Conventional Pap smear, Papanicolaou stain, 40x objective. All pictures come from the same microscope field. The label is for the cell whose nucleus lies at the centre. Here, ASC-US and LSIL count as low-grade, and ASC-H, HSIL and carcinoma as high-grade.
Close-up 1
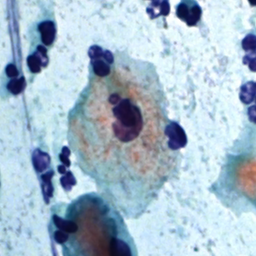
Negative for intraepithelial lesion or malignancy (NILM).
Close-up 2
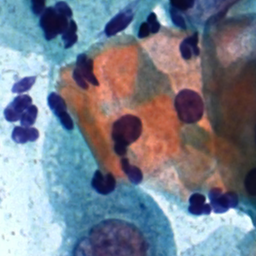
Classified as negative for intraepithelial lesion or malignancy (NILM).
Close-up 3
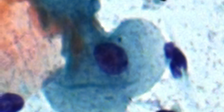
Seen here: negative for intraepithelial lesion or malignancy (NILM).
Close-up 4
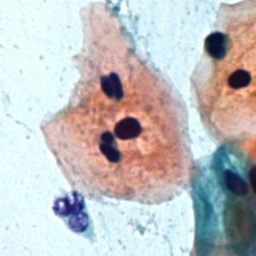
Read as negative for intraepithelial lesion or malignancy (NILM).
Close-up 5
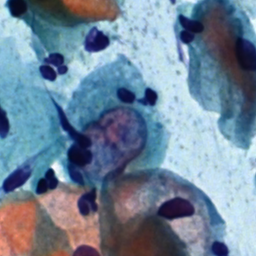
Read as low-grade range, ASC-US to LSIL.
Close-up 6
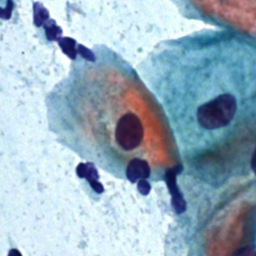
Seen here: negative for intraepithelial lesion or malignancy (NILM).
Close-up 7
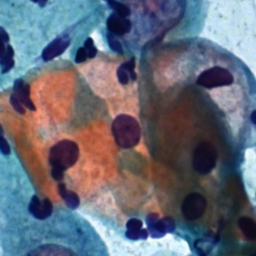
Negative for intraepithelial lesion or malignancy (NILM).
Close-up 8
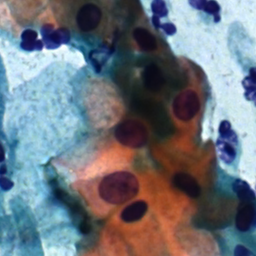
Negative for intraepithelial lesion or malignancy (NILM).